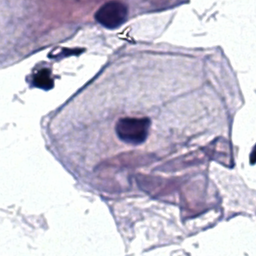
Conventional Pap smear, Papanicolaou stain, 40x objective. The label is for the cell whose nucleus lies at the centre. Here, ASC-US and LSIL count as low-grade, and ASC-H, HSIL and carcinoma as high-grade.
Grade: NILM